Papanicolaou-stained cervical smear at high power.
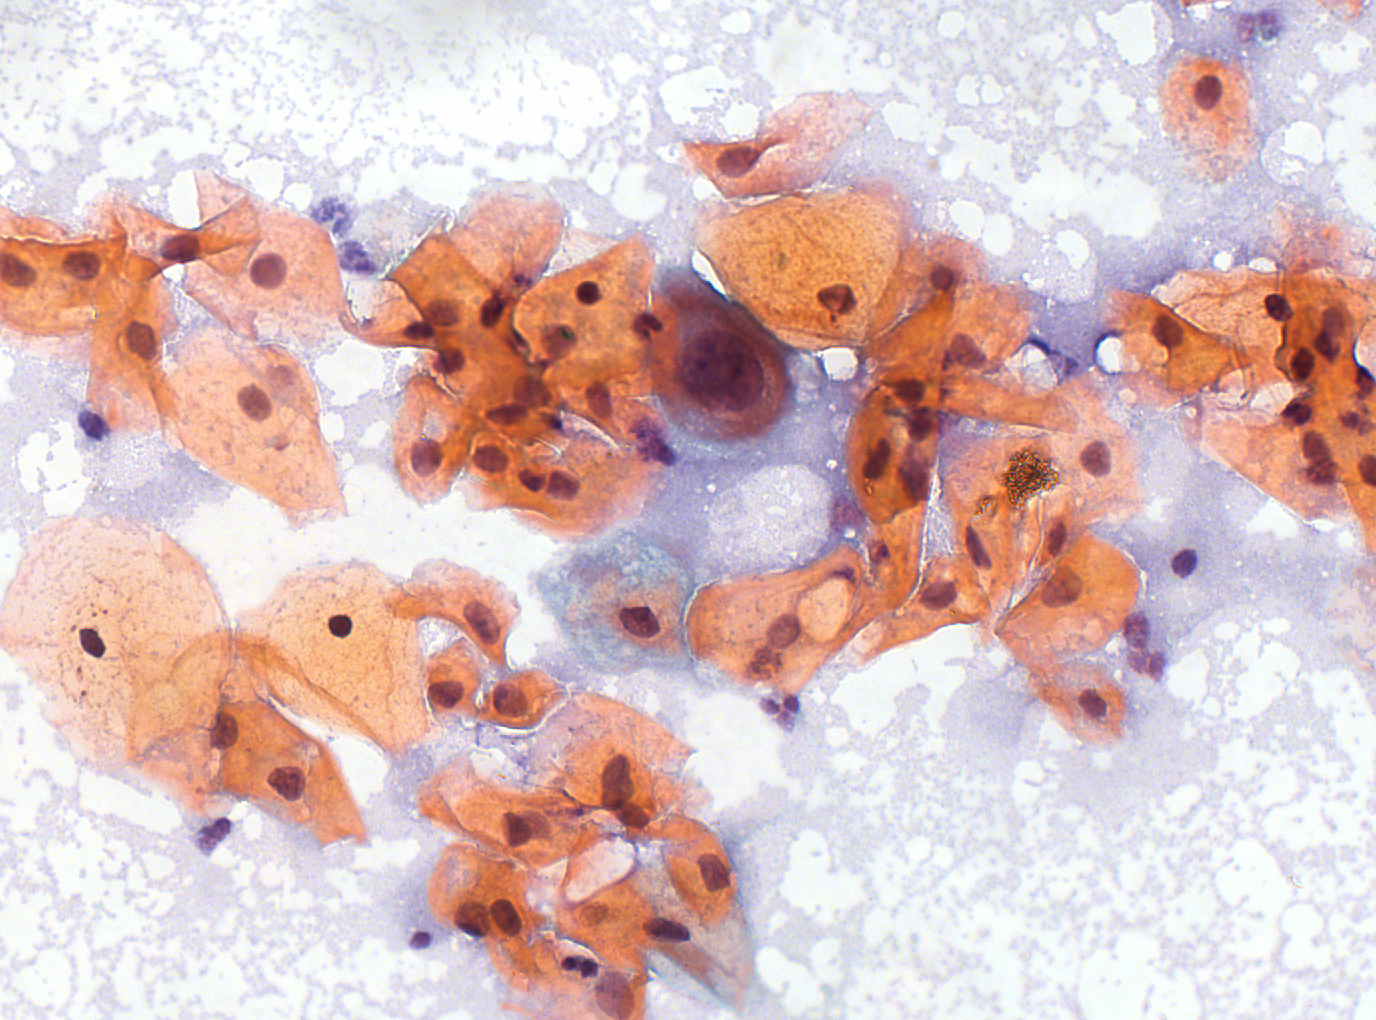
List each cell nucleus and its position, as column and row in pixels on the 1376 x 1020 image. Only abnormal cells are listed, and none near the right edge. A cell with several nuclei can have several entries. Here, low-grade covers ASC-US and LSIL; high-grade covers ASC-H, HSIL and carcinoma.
1. Low-grade range, ASC-US to LSIL: column 722, row 377
Highest grade among these cells: low-grade (ASC-US or LSIL).